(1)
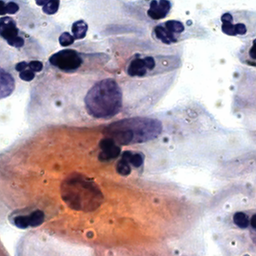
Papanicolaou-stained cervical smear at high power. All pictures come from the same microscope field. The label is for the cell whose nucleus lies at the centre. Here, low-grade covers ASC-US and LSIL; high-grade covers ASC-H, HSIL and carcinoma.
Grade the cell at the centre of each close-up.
Seen here: negative for intraepithelial lesion or malignancy (NILM).
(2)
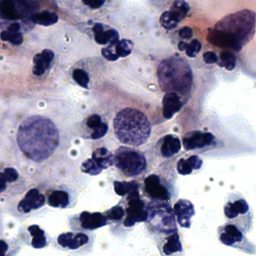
Seen here: negative for intraepithelial lesion or malignancy (NILM).
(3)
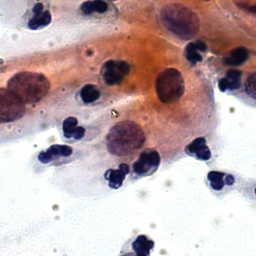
Classified as negative for intraepithelial lesion or malignancy (NILM).
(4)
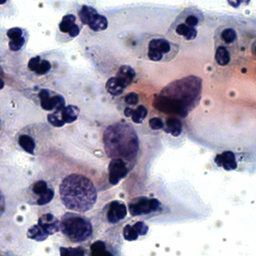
Negative for intraepithelial lesion or malignancy (NILM).
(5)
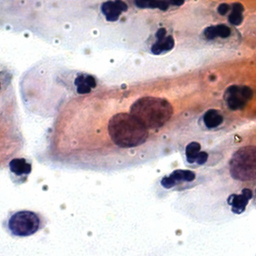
Classified as low-grade (ASC-US or LSIL).
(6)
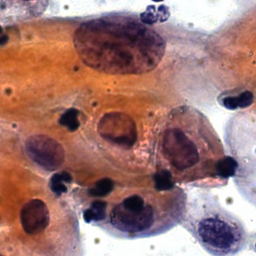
Read as negative for intraepithelial lesion or malignancy (NILM).